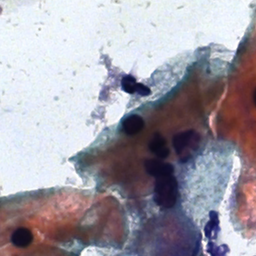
Conventional Pap smear, Papanicolaou stain, 40x objective.
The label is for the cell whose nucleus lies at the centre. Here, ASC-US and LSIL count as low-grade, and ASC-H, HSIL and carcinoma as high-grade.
Seen here: negative (NILM).